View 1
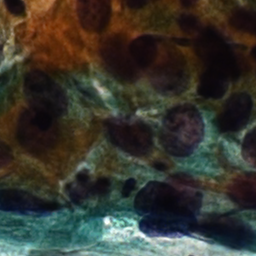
Pap test, conventional preparation, light microscopy.
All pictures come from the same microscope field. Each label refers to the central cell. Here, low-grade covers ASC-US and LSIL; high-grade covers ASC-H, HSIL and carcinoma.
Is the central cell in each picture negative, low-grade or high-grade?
High-grade squamous abnormality (ASC-H, HSIL or carcinoma).
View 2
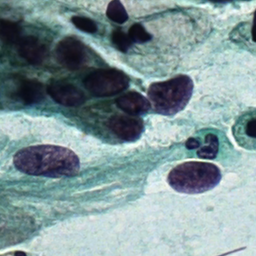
Seen here: high-grade squamous abnormality (ASC-H, HSIL or carcinoma).
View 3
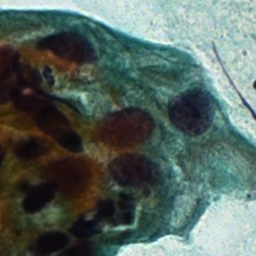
High-grade squamous abnormality (ASC-H, HSIL or carcinoma).
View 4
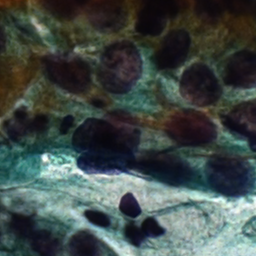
Read as high-grade squamous abnormality (ASC-H, HSIL or carcinoma).
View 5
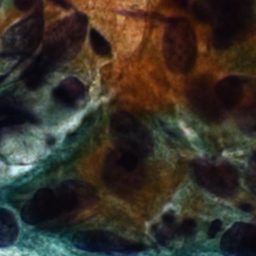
Classified as high-grade squamous abnormality (ASC-H, HSIL or carcinoma).